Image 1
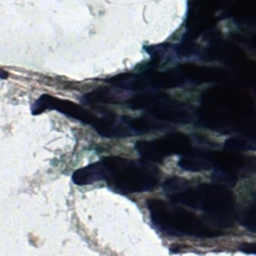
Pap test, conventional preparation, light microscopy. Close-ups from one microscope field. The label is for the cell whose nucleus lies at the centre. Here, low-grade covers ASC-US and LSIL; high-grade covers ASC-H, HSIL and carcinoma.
Seen here: high-grade (ASC-H or worse).
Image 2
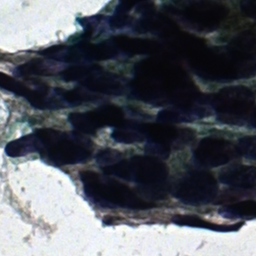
Read as high-grade (ASC-H or worse).
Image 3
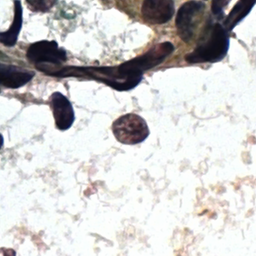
Seen here: high-grade (ASC-H or worse).